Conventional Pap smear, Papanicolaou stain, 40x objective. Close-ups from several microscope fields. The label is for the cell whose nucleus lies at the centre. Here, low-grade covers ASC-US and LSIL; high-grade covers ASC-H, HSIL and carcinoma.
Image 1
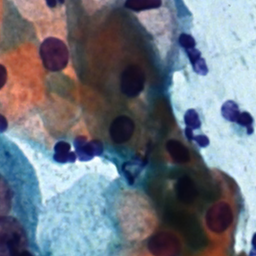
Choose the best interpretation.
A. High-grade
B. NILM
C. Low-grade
B. NILM
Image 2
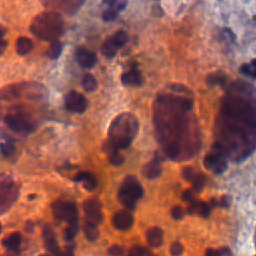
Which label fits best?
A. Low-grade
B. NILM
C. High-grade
B. NILM
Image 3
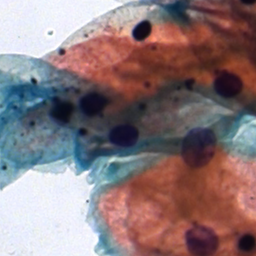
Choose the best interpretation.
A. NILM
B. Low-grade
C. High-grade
A. NILM